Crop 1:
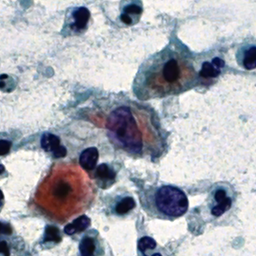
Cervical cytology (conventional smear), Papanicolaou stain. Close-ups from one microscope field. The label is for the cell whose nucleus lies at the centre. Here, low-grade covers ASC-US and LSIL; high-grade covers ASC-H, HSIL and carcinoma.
High-grade.
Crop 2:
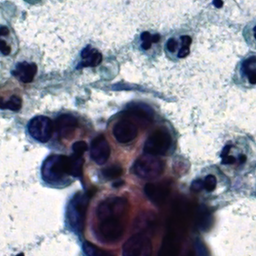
Interpretation: high-grade.
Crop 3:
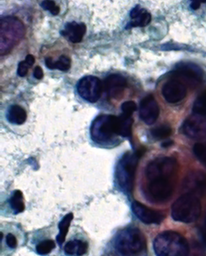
Read as high-grade.
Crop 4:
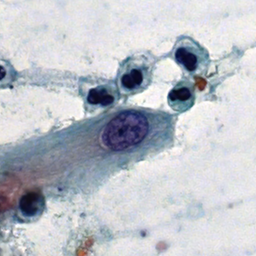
Seen here: low-grade range, ASC-US to LSIL.
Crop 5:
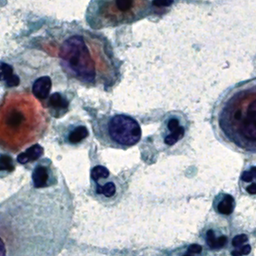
Classified as high-grade.
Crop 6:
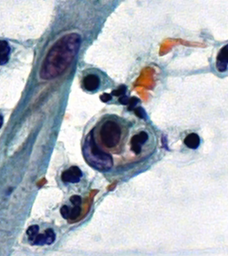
Seen here: high-grade.